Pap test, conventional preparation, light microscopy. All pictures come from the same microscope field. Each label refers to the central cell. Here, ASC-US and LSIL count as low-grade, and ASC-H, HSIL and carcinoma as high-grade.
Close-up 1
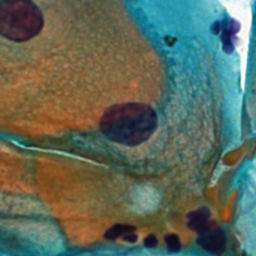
{"grade": "low-grade"}
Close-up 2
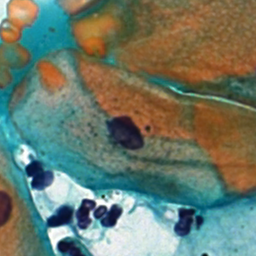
{"grade": "NILM"}
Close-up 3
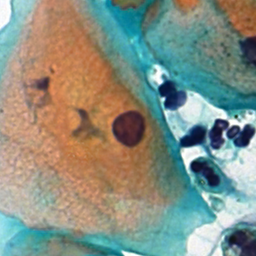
{"grade": "NILM"}
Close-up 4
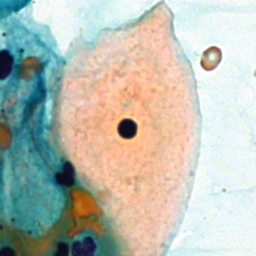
{"grade": "NILM"}